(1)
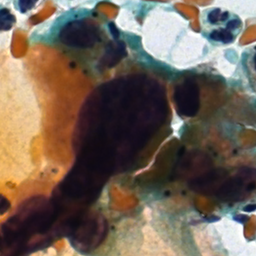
Pap test, conventional preparation, light microscopy.
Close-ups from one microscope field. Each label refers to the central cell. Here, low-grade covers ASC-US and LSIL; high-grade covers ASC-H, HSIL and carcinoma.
Classified as high-grade squamous abnormality (ASC-H, HSIL or carcinoma).
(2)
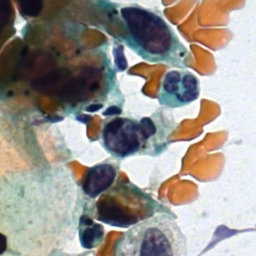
Interpretation: high-grade squamous abnormality (ASC-H, HSIL or carcinoma).